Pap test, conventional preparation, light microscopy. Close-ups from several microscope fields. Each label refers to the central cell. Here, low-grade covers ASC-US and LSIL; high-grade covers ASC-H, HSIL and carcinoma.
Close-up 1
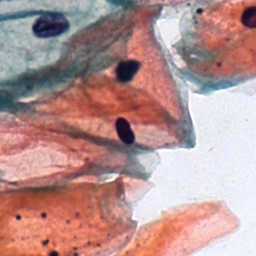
Classified as negative (NILM).
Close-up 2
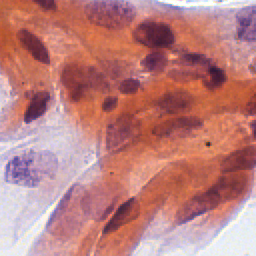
Classified as low-grade (ASC-US or LSIL).
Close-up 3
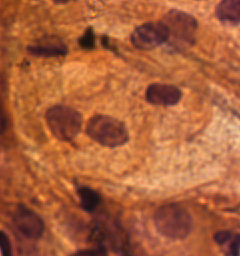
Classified as negative (NILM).
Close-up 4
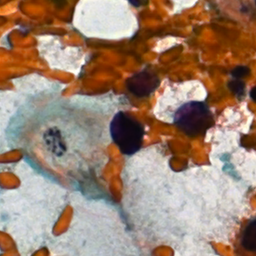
Read as high-grade range, ASC-H to squamous cell carcinoma.
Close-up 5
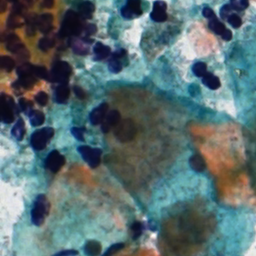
Negative (NILM).
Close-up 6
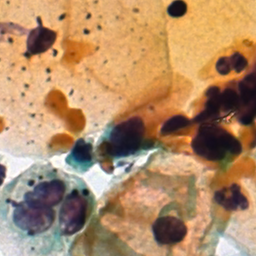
Read as high-grade range, ASC-H to squamous cell carcinoma.
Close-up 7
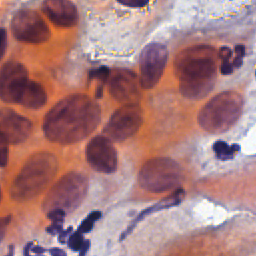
Seen here: negative (NILM).
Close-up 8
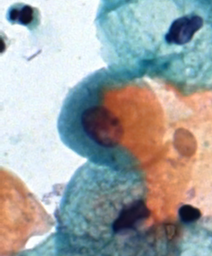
Read as negative (NILM).